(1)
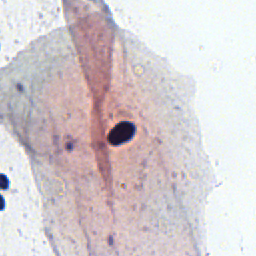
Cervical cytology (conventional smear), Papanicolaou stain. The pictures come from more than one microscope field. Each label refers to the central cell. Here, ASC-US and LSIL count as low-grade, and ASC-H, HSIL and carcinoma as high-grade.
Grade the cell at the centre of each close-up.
NILM.
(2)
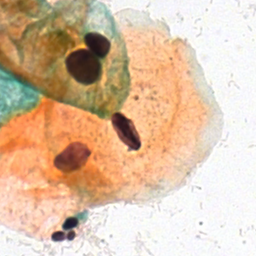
NILM.
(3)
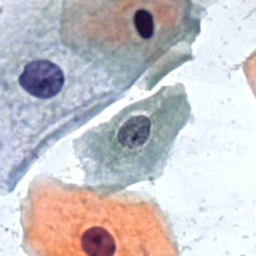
Seen here: NILM.
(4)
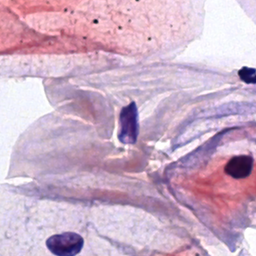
Classified as NILM.
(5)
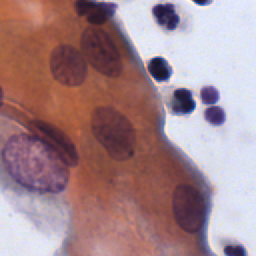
Classified as low-grade.
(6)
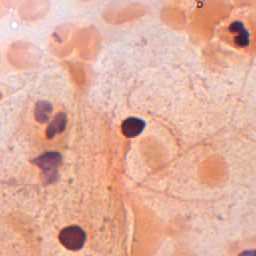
NILM.
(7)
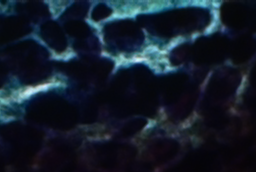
High-grade (ASC-H or worse).
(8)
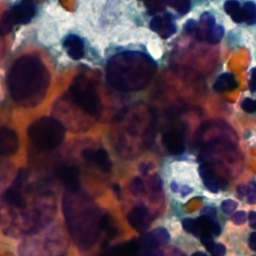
Classified as high-grade (ASC-H or worse).